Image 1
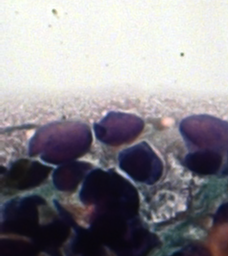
Conventional Pap smear, Papanicolaou stain, 40x objective.
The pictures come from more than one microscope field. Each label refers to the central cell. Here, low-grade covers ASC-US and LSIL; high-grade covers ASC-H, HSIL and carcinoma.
Grade: high-grade (ASC-H or worse)
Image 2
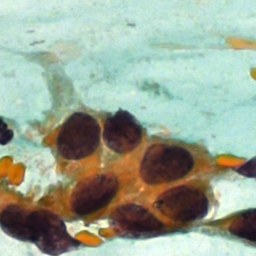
Grade: high-grade (ASC-H or worse)
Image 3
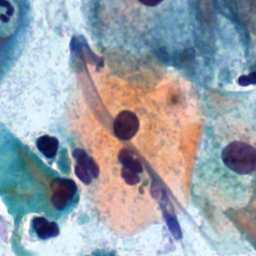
Grade: NILM